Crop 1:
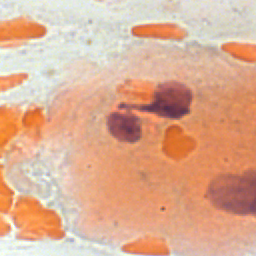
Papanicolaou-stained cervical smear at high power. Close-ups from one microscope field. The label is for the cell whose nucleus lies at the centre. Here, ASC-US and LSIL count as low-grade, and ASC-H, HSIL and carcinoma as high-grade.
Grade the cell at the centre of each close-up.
Interpretation: NILM.
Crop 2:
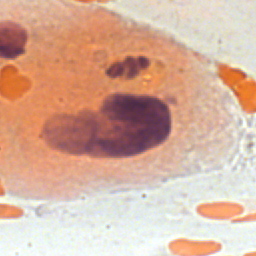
Seen here: low-grade range, ASC-US to LSIL.
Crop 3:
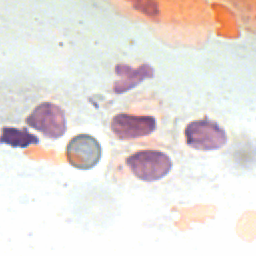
Seen here: NILM.
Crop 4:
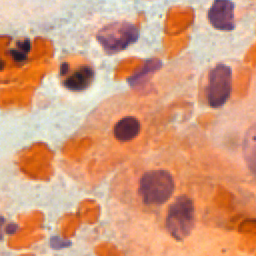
Read as NILM.
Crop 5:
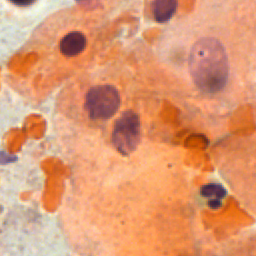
NILM.